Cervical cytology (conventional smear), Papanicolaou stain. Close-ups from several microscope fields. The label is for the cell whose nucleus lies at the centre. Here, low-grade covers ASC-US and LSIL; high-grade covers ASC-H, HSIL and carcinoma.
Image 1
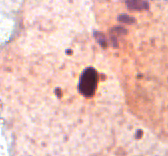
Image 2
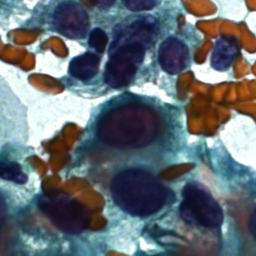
Image 1: NILM
Image 2: high-grade squamous abnormality (ASC-H, HSIL or carcinoma)